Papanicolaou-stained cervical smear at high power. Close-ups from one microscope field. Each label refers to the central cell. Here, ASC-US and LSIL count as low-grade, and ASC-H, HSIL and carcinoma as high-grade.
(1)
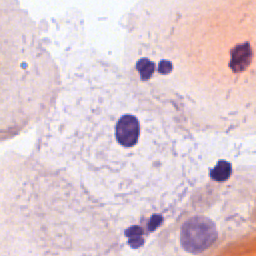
{"grade": "NILM"}
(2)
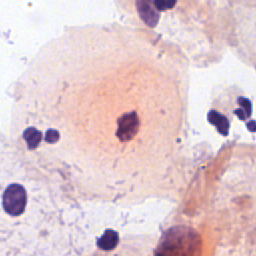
{"grade": "NILM"}
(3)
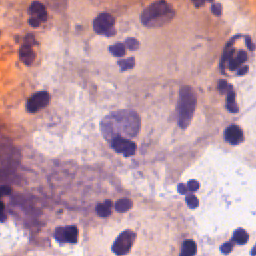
{"grade": "NILM"}
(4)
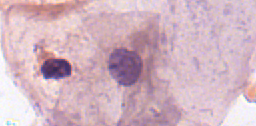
{"grade": "NILM"}
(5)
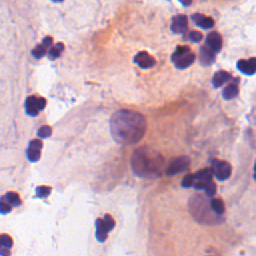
{"grade": "NILM"}